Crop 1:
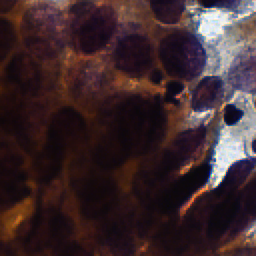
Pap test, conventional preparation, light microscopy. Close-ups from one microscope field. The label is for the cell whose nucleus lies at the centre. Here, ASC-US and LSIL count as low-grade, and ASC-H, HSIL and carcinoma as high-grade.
Seen here: high-grade (ASC-H or worse).
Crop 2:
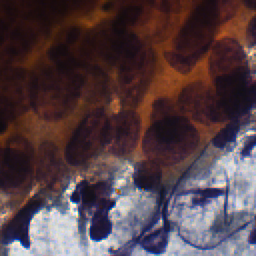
High-grade (ASC-H or worse).
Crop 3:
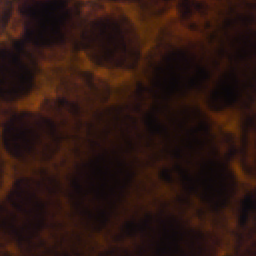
Read as high-grade (ASC-H or worse).
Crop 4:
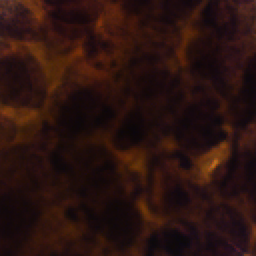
Interpretation: high-grade (ASC-H or worse).
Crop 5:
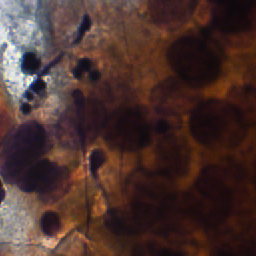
High-grade (ASC-H or worse).
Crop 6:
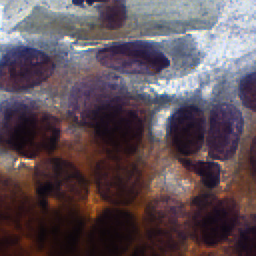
Classified as high-grade (ASC-H or worse).